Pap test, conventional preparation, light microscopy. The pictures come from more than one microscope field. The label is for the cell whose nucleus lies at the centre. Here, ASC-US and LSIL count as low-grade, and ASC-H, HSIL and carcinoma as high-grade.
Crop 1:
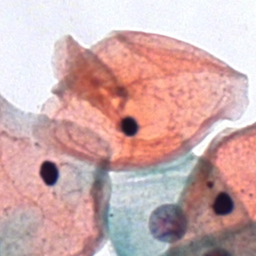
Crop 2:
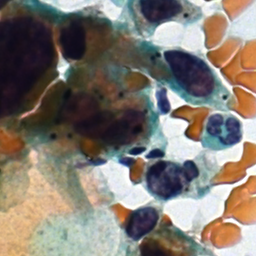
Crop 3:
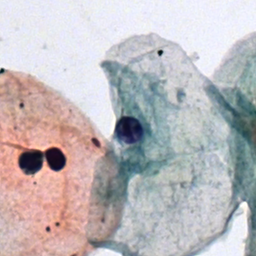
Crop 1: NILM
Crop 2: high-grade range, ASC-H to squamous cell carcinoma
Crop 3: NILM